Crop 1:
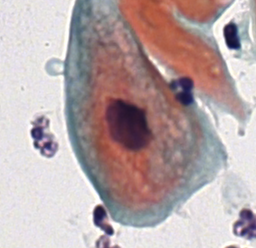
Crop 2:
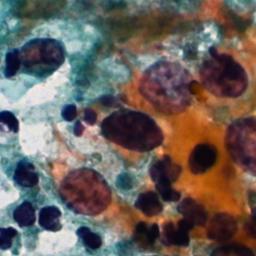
Pap test, conventional preparation, light microscopy.
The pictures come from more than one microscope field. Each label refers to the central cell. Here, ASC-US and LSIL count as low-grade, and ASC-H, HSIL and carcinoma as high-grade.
{"crop_1": "low-grade", "crop_2": "high-grade"}